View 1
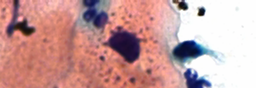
Pap test, conventional preparation, light microscopy.
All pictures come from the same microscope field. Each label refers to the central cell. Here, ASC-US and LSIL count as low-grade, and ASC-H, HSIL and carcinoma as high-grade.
{"grade": "NILM"}
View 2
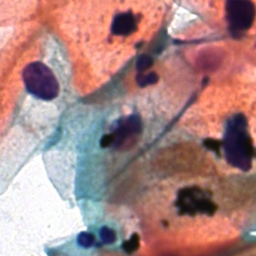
{"grade": "NILM"}
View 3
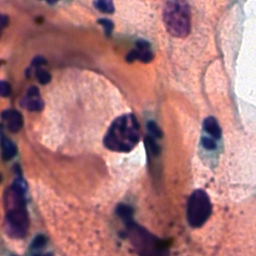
{"grade": "low-grade"}
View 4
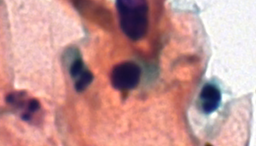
{"grade": "NILM"}